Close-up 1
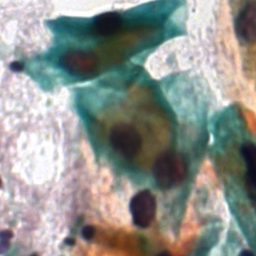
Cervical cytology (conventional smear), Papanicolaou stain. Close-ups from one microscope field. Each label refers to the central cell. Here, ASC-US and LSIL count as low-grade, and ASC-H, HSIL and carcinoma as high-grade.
Grade: negative for intraepithelial lesion or malignancy (NILM)
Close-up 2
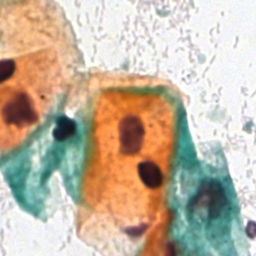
Grade: negative for intraepithelial lesion or malignancy (NILM)
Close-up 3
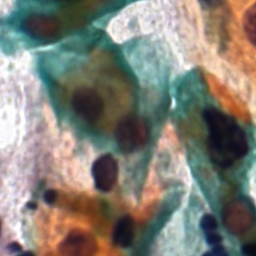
Grade: negative for intraepithelial lesion or malignancy (NILM)